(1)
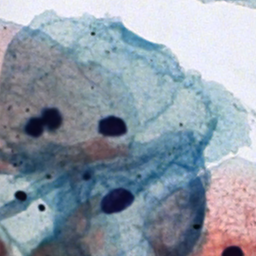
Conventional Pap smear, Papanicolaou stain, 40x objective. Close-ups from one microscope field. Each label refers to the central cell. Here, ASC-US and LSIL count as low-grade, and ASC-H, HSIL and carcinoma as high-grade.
Interpretation: negative (NILM).
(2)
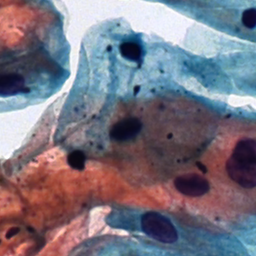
Negative (NILM).
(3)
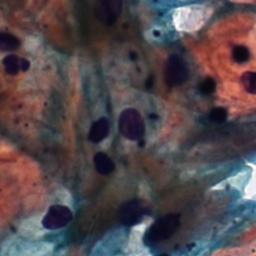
Negative (NILM).
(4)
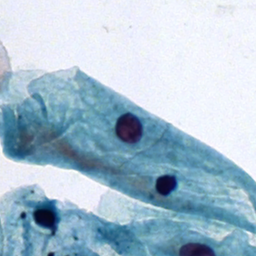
Classified as negative (NILM).
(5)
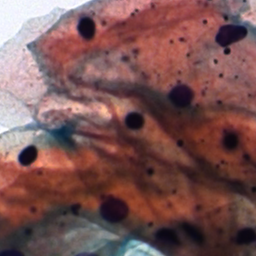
Interpretation: negative (NILM).
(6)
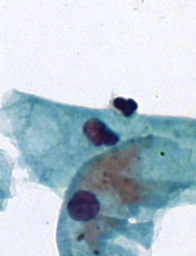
Seen here: negative (NILM).